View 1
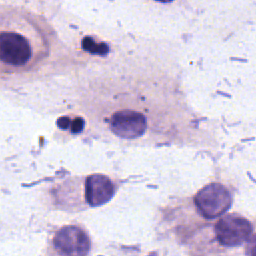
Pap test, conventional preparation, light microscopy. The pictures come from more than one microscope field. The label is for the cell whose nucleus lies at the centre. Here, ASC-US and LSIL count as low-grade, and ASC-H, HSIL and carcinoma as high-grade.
Classified as NILM.
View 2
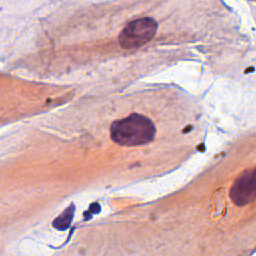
NILM.
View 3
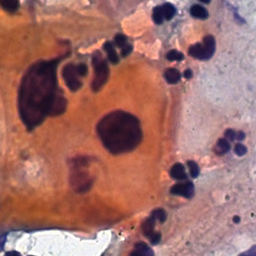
Read as low-grade.
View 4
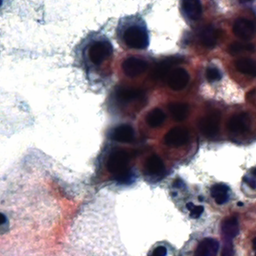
Classified as high-grade (ASC-H or worse).
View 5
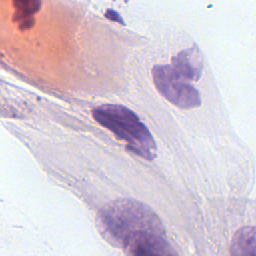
Classified as low-grade.
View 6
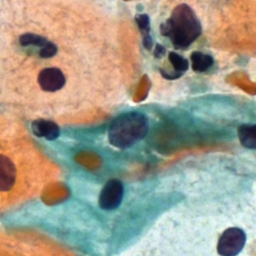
Interpretation: NILM.
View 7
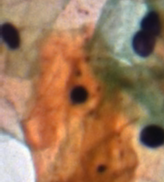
Read as NILM.
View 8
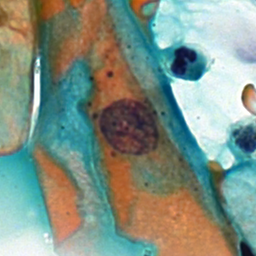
Interpretation: low-grade.